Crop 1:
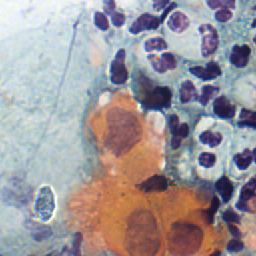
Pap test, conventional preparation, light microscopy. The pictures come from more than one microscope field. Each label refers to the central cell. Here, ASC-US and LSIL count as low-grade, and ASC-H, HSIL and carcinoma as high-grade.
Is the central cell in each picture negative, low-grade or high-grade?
Classified as negative (NILM).
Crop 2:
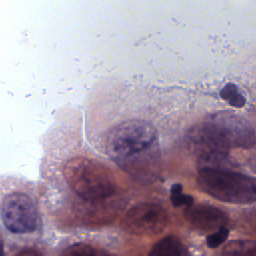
Seen here: high-grade squamous abnormality (ASC-H, HSIL or carcinoma).
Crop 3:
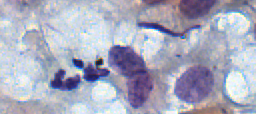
Read as negative (NILM).
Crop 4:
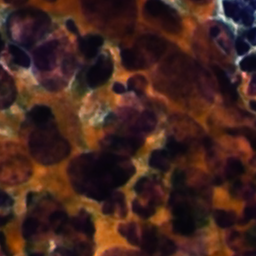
High-grade squamous abnormality (ASC-H, HSIL or carcinoma).
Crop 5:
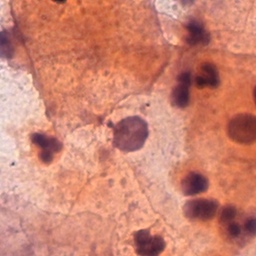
Seen here: negative (NILM).
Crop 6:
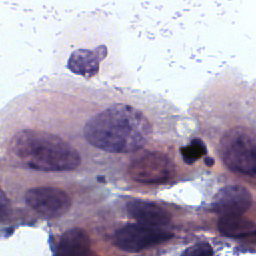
Read as atypical or low-grade squamous change (ASC-US or LSIL).
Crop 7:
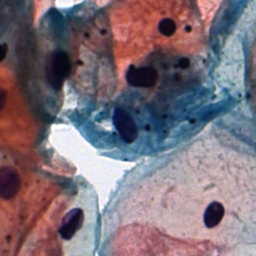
Read as negative (NILM).
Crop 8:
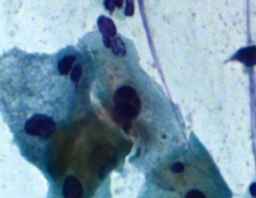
Classified as negative (NILM).